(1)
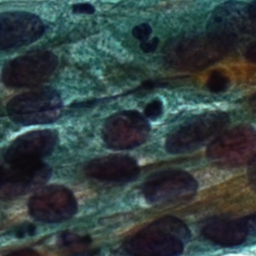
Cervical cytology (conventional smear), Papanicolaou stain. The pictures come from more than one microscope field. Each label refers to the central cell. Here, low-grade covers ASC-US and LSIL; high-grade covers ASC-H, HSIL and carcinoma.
Grade: high-grade
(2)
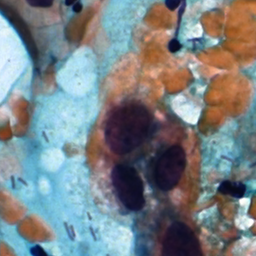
Grade: high-grade
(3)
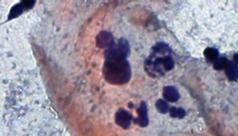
Grade: NILM
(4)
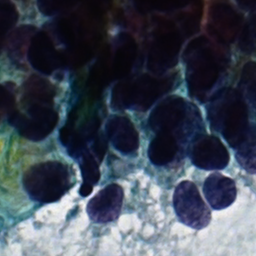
Grade: high-grade